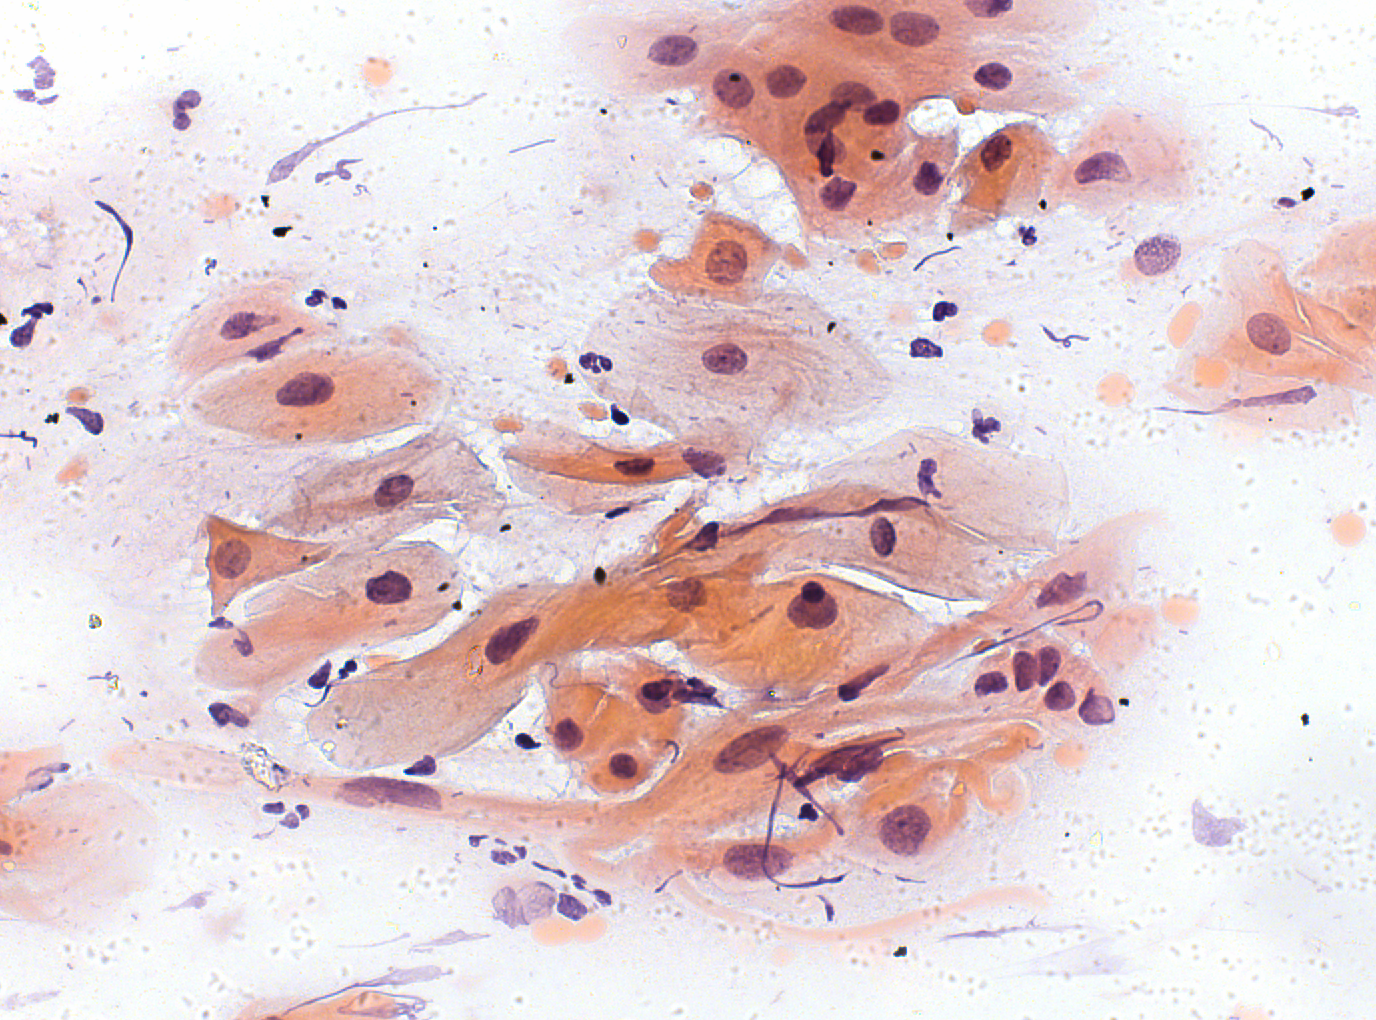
Conventional Pap smear, Papanicolaou stain, 40x objective.
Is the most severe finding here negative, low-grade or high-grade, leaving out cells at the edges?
Low-grade range, ASC-US to LSIL.
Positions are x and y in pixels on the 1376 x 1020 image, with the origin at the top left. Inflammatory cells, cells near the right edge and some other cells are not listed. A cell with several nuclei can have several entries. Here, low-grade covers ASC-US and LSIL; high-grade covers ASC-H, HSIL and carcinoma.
1. NILM: x=853, y=19
2. NILM: x=910, y=27
3. NILM: x=683, y=55
4. NILM: x=997, y=70
5. NILM: x=792, y=81
6. NILM: x=723, y=86
7. NILM: x=858, y=90
8. NILM: x=823, y=106
9. NILM: x=879, y=117
10. NILM: x=829, y=131
11. NILM: x=994, y=151
12. NILM: x=1110, y=167
13. NILM: x=938, y=175
14. NILM: x=834, y=185
15. NILM: x=1145, y=241
16. NILM: x=727, y=260
17. NILM: x=235, y=314
18. NILM: x=1264, y=322
19. NILM: x=727, y=340
20. NILM: x=305, y=386
21. NILM: x=714, y=455
22. NILM: x=623, y=464
23. NILM: x=408, y=485
24. NILM: x=890, y=528
25. NILM: x=240, y=554
26. NILM: x=384, y=586
27. Low-grade: x=1064, y=597
28. NILM: x=692, y=599
29. NILM: x=803, y=610
30. Low-grade: x=509, y=630
31. NILM: x=1045, y=662
32. NILM: x=1029, y=664
33. NILM: x=995, y=677
34. Low-grade: x=864, y=678
35. NILM: x=1065, y=695
36. NILM: x=660, y=699
37. NILM: x=1095, y=708
38. NILM: x=565, y=737
39. Low-grade: x=750, y=741
40. Low-grade: x=849, y=756
41. NILM: x=632, y=760
42. Low-grade: x=394, y=791
43. Low-grade: x=905, y=832
44. Low-grade: x=755, y=856